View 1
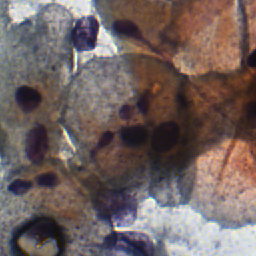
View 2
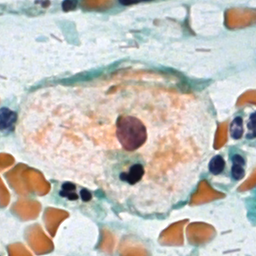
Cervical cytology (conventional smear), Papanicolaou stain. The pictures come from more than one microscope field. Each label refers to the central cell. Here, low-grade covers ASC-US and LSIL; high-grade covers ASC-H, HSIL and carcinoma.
View 1: negative (NILM)
View 2: negative (NILM)